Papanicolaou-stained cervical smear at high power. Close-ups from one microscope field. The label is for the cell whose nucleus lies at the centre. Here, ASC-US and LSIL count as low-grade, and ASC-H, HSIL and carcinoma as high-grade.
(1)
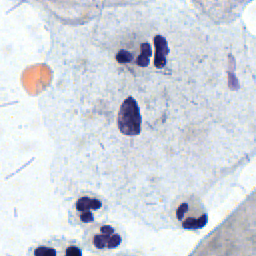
{"grade": "NILM"}
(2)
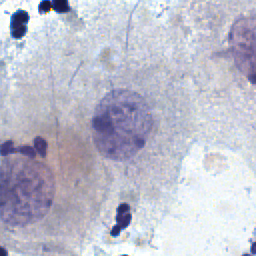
{"grade": "low-grade"}
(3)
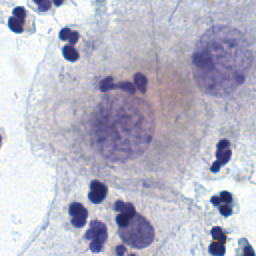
{"grade": "low-grade"}